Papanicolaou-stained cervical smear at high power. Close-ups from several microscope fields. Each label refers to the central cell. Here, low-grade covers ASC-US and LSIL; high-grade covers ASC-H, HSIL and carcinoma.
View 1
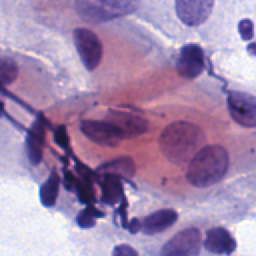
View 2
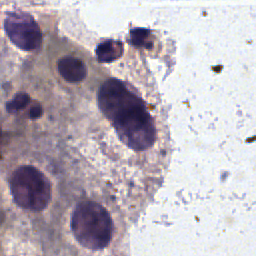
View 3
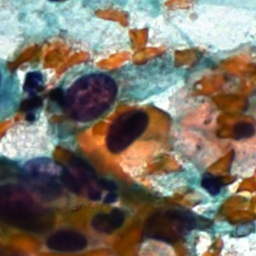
{"view_1": "NILM", "view_2": "low-grade", "view_3": "high-grade"}